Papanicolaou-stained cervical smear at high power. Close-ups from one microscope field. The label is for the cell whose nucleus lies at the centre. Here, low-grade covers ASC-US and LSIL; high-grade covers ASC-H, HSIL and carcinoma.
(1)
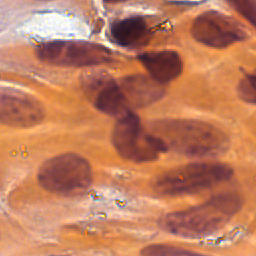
Read as low-grade.
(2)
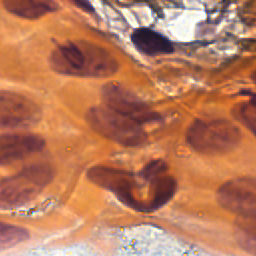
Interpretation: low-grade.
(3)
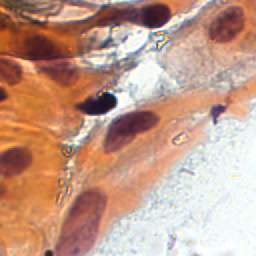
Interpretation: low-grade.